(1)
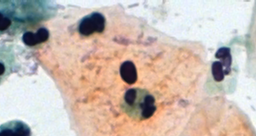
Cervical cytology (conventional smear), Papanicolaou stain.
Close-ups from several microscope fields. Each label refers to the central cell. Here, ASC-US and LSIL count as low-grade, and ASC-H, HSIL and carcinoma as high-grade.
Seen here: negative for intraepithelial lesion or malignancy (NILM).
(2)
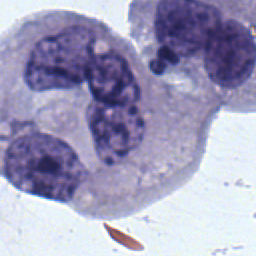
Interpretation: low-grade.
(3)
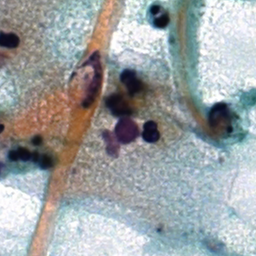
Interpretation: negative for intraepithelial lesion or malignancy (NILM).
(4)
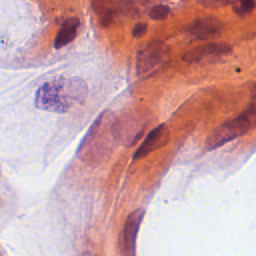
Read as low-grade.
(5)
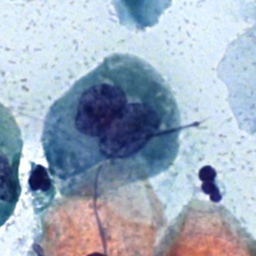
Seen here: low-grade.
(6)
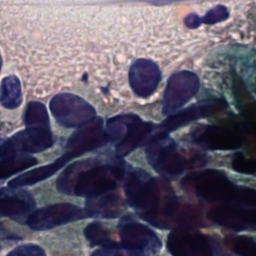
Interpretation: high-grade range, ASC-H to squamous cell carcinoma.
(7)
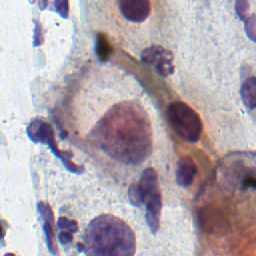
Interpretation: low-grade.
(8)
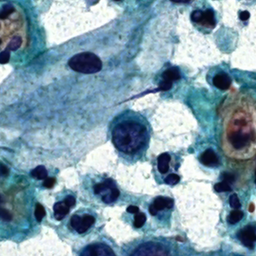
Read as high-grade range, ASC-H to squamous cell carcinoma.